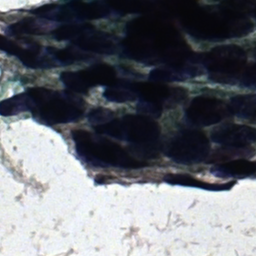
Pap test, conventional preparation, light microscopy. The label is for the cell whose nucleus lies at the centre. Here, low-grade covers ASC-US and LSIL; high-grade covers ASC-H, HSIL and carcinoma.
Grade: high-grade (ASC-H or worse)